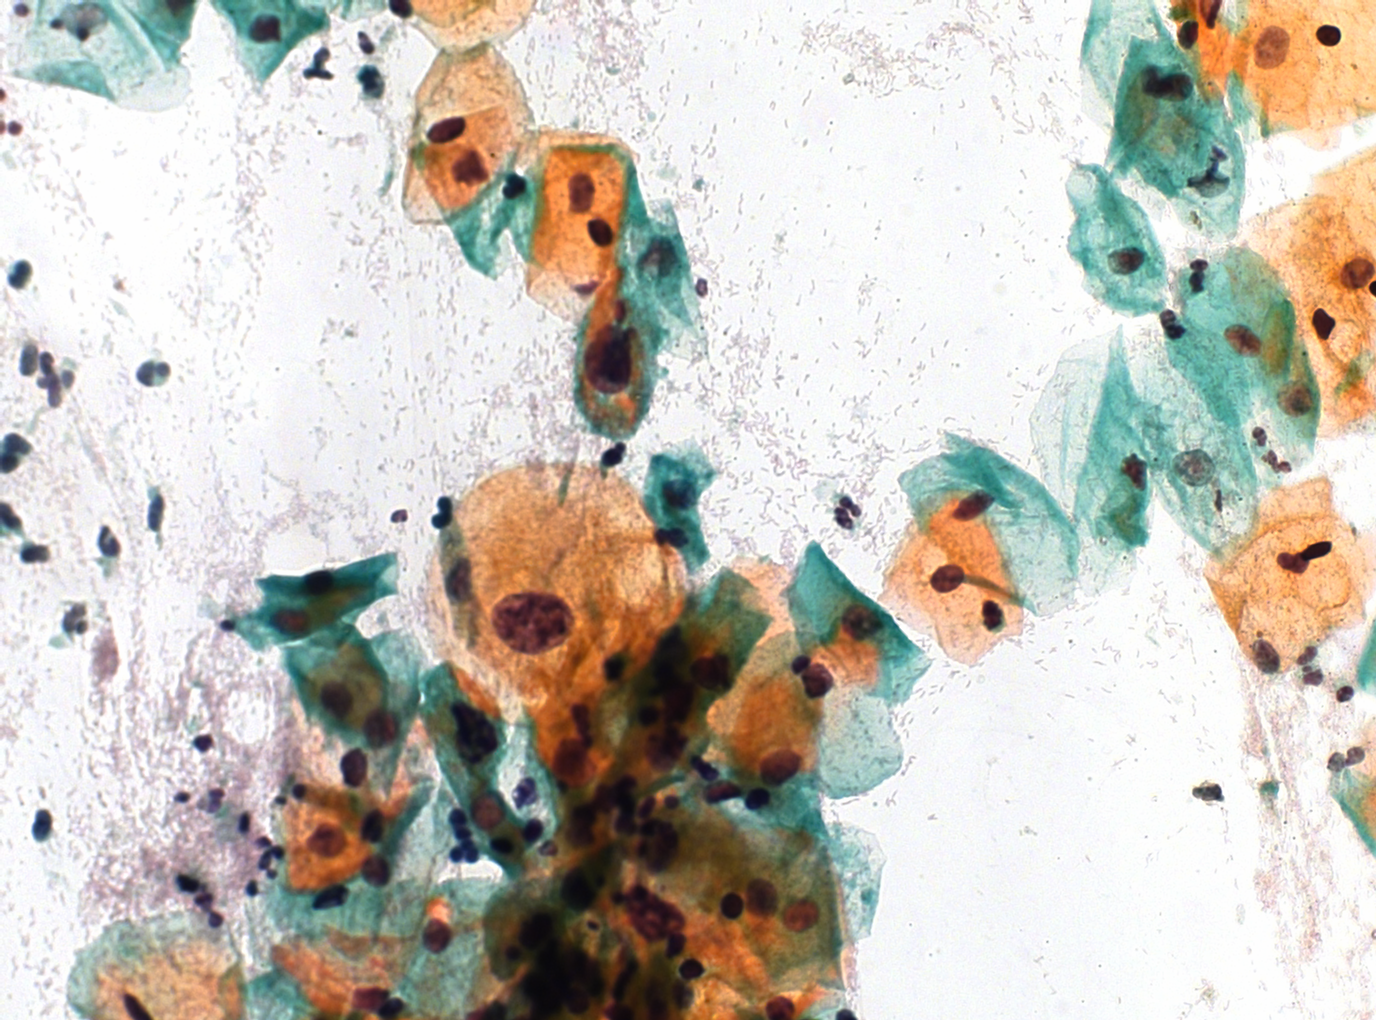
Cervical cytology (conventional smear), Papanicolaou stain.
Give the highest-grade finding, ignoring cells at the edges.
Low-grade (ASC-US or LSIL).
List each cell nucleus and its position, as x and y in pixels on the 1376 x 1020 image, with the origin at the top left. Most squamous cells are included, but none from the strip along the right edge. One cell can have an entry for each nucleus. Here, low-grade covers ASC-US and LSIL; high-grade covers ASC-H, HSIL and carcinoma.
NILM at x=264, y=27
NILM at x=1190, y=29
NILM at x=1177, y=86
NILM at x=450, y=125
NILM at x=1213, y=182
NILM at x=578, y=186
NILM at x=602, y=236
NILM at x=1129, y=260
NILM at x=1243, y=339
Low-grade at x=610, y=357
NILM at x=1193, y=464
NILM at x=1132, y=466
NILM at x=680, y=489
NILM at x=977, y=503
NILM at x=952, y=578
NILM at x=317, y=580
NILM at x=997, y=615
Low-grade at x=534, y=620
NILM at x=295, y=622
NILM at x=865, y=623
NILM at x=1265, y=657
NILM at x=708, y=672
NILM at x=820, y=680
NILM at x=339, y=687
NILM at x=377, y=723
Low-grade at x=475, y=733
NILM at x=663, y=753
NILM at x=362, y=765
NILM at x=778, y=768
NILM at x=574, y=772
NILM at x=489, y=808
NILM at x=377, y=827
NILM at x=324, y=843
Low-grade at x=660, y=844
NILM at x=379, y=865
NILM at x=763, y=894
NILM at x=329, y=899
NILM at x=733, y=904
Low-grade at x=653, y=914
NILM at x=803, y=914
NILM at x=548, y=924
NILM at x=530, y=934
NILM at x=435, y=935
NILM at x=690, y=964
NILM at x=140, y=1010
NILM at x=780, y=1010
Listed nuclei by grade: 41 NILM and 5 low-grade.